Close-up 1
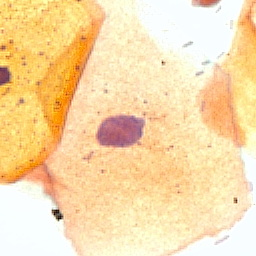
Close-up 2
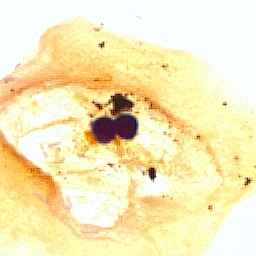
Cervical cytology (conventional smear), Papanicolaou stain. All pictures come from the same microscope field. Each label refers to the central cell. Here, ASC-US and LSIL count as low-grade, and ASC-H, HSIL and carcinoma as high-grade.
Close-up 1: negative (NILM)
Close-up 2: low-grade